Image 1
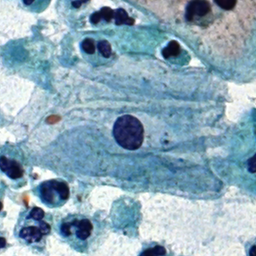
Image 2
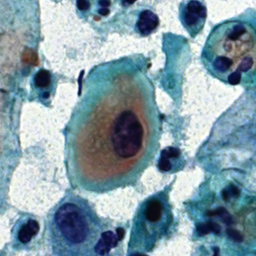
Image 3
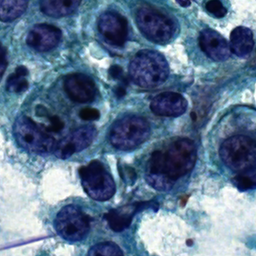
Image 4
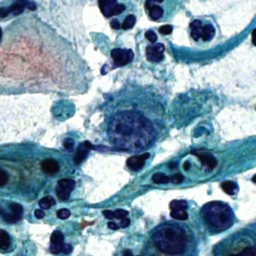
Cervical cytology (conventional smear), Papanicolaou stain.
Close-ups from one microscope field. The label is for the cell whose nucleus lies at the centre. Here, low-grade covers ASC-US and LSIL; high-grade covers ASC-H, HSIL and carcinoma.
Image 1: atypical or low-grade squamous change (ASC-US or LSIL)
Image 2: atypical or low-grade squamous change (ASC-US or LSIL)
Image 3: high-grade
Image 4: high-grade